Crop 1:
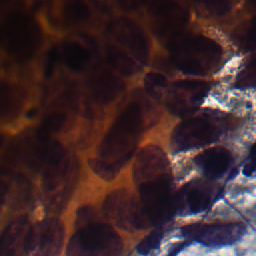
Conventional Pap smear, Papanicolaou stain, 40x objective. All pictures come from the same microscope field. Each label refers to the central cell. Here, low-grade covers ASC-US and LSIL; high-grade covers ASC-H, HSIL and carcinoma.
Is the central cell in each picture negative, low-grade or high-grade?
Classified as high-grade.
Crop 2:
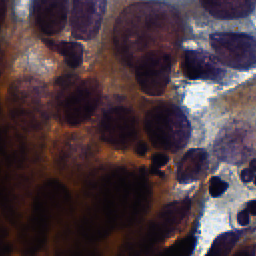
High-grade.
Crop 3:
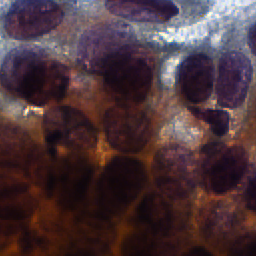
Interpretation: high-grade.